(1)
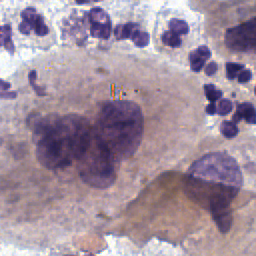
Papanicolaou-stained cervical smear at high power.
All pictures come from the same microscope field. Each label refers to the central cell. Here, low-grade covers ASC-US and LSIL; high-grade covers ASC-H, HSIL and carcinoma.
Read as low-grade (ASC-US or LSIL).
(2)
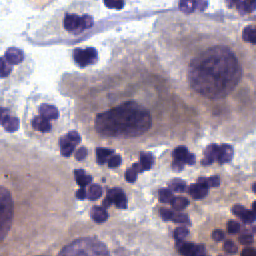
Classified as low-grade (ASC-US or LSIL).
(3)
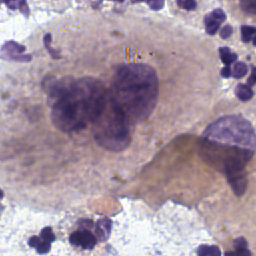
Read as low-grade (ASC-US or LSIL).
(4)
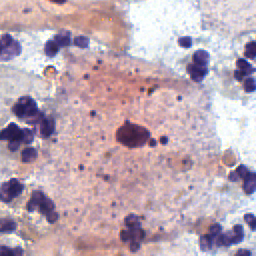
Classified as negative for intraepithelial lesion or malignancy (NILM).
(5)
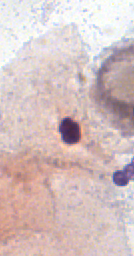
Read as negative for intraepithelial lesion or malignancy (NILM).
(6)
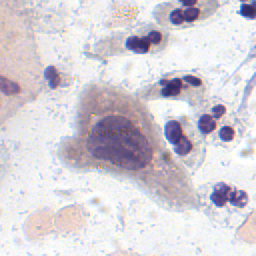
Read as low-grade (ASC-US or LSIL).